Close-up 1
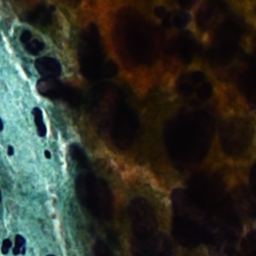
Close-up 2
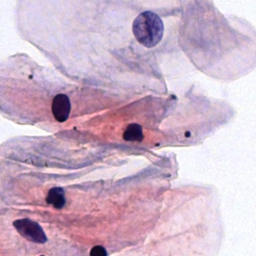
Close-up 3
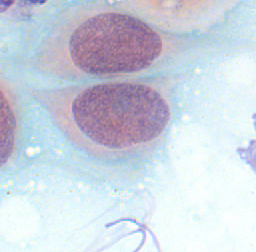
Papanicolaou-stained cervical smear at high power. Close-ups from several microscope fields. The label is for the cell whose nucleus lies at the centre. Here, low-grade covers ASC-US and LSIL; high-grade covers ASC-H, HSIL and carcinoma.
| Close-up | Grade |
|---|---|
| 1 | high-grade (ASC-H or worse) |
| 2 | negative (NILM) |
| 3 | high-grade (ASC-H or worse) |